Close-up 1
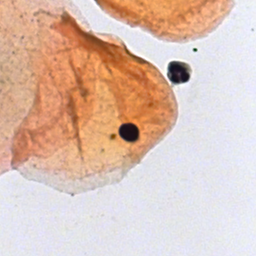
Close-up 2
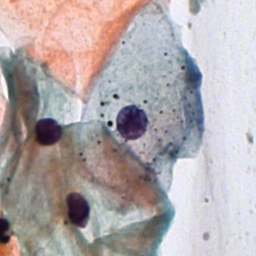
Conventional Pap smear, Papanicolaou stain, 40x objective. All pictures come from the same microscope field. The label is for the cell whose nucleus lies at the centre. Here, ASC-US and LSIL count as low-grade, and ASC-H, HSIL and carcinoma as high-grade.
Close-up 1: NILM
Close-up 2: NILM